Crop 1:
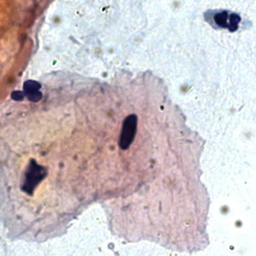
Pap test, conventional preparation, light microscopy.
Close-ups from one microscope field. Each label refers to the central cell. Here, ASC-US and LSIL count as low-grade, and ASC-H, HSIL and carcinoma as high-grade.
Grade: NILM
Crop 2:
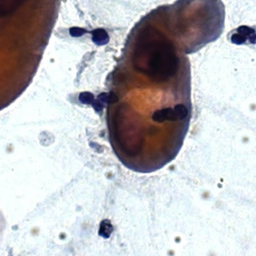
Grade: low-grade range, ASC-US to LSIL
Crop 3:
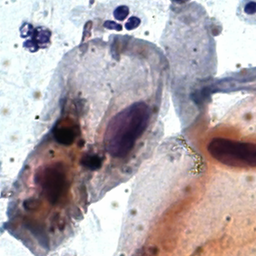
Grade: low-grade range, ASC-US to LSIL